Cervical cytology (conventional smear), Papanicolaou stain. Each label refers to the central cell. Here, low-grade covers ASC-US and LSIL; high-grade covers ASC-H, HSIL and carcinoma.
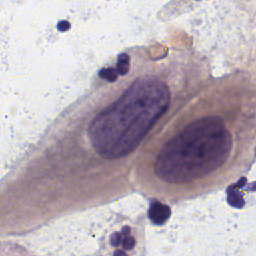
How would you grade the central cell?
Low-grade range, ASC-US to LSIL.